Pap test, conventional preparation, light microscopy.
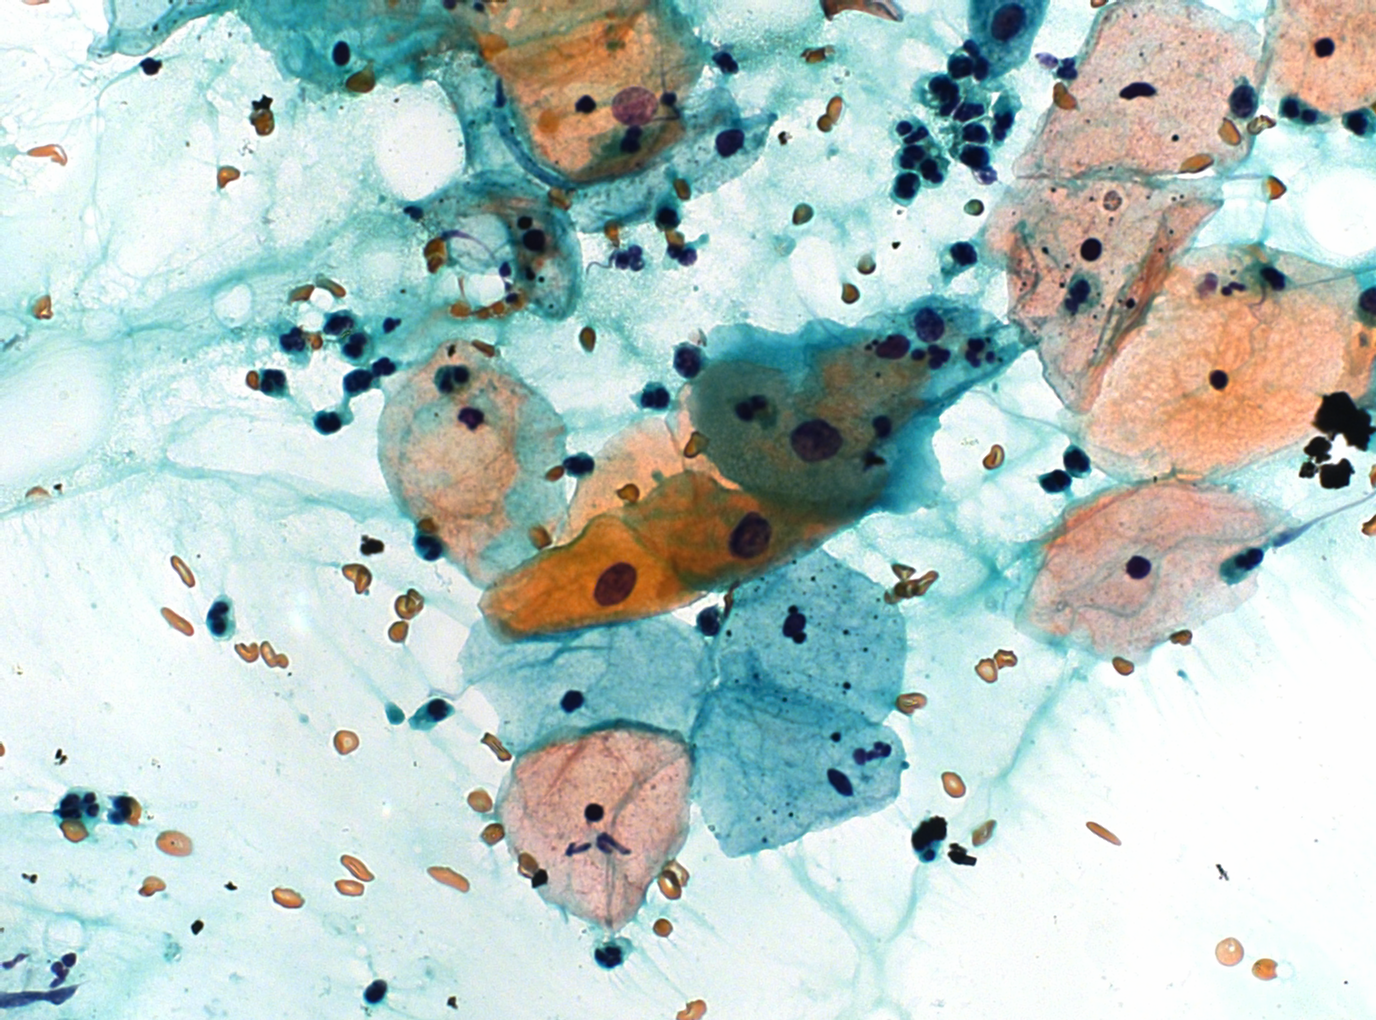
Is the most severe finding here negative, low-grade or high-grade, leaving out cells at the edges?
Low-grade (ASC-US or LSIL).
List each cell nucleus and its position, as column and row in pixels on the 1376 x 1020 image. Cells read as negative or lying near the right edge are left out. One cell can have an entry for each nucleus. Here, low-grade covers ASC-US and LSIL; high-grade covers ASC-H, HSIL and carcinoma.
Low-grade range, ASC-US to LSIL: column 1012, row 22; column 638, row 107; column 931, row 325; column 818, row 438; column 755, row 534; column 617, row 583